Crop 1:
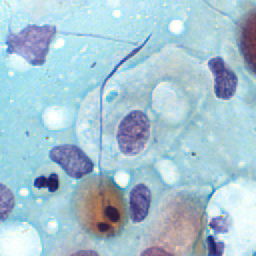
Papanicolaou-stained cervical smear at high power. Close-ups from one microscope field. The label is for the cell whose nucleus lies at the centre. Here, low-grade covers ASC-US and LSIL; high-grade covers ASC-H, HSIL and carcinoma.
{"grade": "NILM"}
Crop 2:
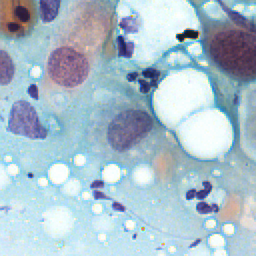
{"grade": "NILM"}
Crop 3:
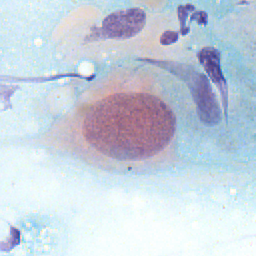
{"grade": "high-grade"}